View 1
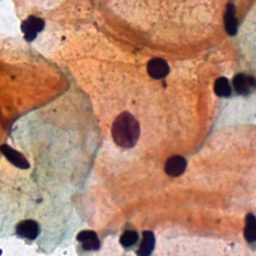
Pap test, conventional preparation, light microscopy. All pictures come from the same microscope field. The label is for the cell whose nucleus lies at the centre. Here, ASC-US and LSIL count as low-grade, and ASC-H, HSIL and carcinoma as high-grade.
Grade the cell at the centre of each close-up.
Interpretation: negative for intraepithelial lesion or malignancy (NILM).
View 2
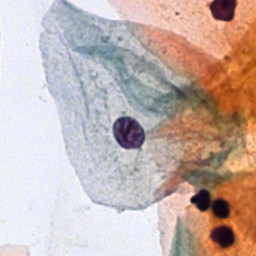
Seen here: negative for intraepithelial lesion or malignancy (NILM).
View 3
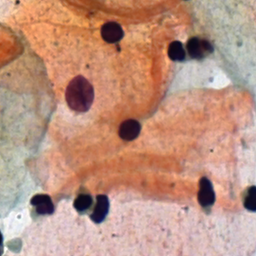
Read as negative for intraepithelial lesion or malignancy (NILM).
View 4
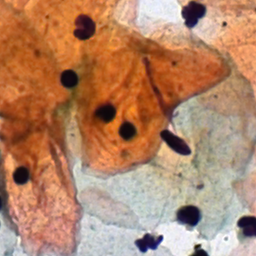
Classified as negative for intraepithelial lesion or malignancy (NILM).